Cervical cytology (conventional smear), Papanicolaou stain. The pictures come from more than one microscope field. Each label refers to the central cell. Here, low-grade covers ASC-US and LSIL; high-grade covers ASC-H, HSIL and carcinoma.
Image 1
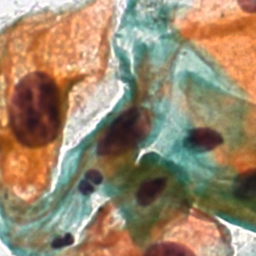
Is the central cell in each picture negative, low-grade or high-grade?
Read as low-grade (ASC-US or LSIL).
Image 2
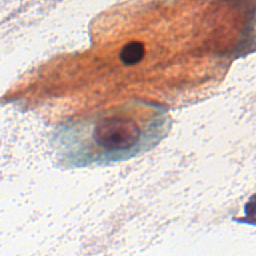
Classified as negative (NILM).
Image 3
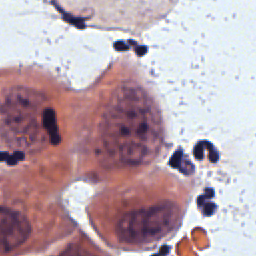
Interpretation: high-grade.
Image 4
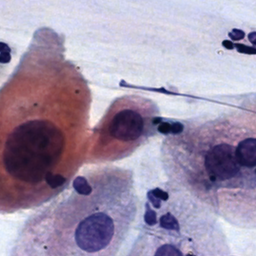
Negative (NILM).